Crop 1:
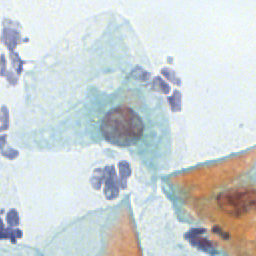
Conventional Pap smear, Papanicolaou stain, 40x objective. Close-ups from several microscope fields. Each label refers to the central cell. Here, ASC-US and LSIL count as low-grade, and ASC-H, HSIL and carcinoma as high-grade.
{"grade": "NILM"}
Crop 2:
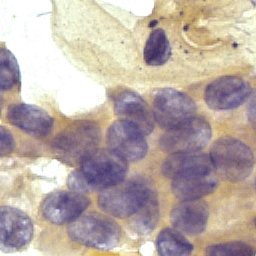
{"grade": "NILM"}
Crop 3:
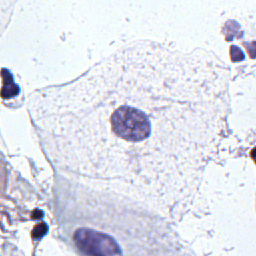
{"grade": "NILM"}
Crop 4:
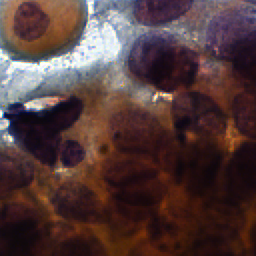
{"grade": "high-grade"}